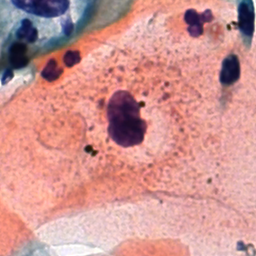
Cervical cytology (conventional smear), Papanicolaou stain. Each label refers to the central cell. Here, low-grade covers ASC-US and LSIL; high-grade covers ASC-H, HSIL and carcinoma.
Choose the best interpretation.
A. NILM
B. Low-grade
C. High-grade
B. Low-grade